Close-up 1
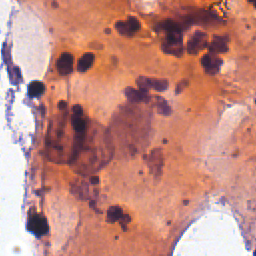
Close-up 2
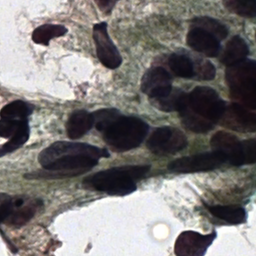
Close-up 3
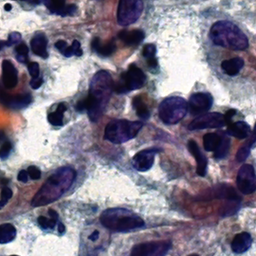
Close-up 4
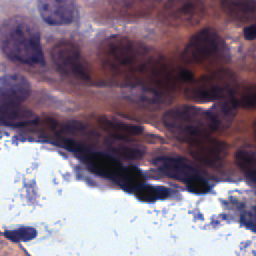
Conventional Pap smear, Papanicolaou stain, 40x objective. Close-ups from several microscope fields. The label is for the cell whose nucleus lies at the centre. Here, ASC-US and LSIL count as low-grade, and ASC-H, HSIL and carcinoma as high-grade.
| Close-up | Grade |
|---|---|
| 1 | low-grade (ASC-US or LSIL) |
| 2 | high-grade range, ASC-H to squamous cell carcinoma |
| 3 | high-grade range, ASC-H to squamous cell carcinoma |
| 4 | high-grade range, ASC-H to squamous cell carcinoma |